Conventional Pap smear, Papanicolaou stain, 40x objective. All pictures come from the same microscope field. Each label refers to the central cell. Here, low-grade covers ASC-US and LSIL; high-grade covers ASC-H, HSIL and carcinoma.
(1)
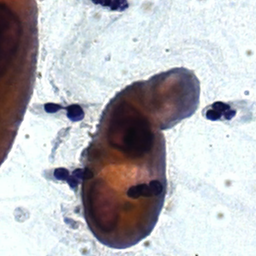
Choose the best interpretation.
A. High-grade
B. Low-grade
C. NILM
B. Low-grade
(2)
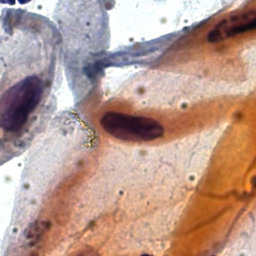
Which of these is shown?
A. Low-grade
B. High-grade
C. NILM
A. Low-grade